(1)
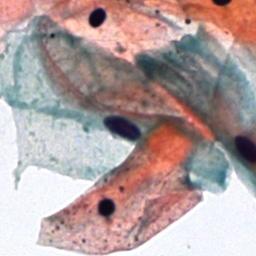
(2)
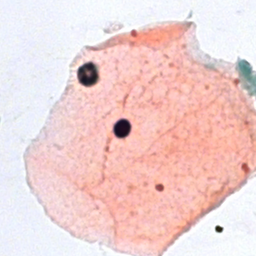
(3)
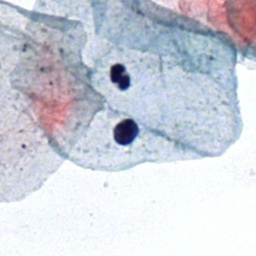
Conventional Pap smear, Papanicolaou stain, 40x objective.
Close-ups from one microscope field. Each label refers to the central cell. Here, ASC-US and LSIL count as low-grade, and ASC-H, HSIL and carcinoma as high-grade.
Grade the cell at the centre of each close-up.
Image 1: negative (NILM)
Image 2: negative (NILM)
Image 3: negative (NILM)